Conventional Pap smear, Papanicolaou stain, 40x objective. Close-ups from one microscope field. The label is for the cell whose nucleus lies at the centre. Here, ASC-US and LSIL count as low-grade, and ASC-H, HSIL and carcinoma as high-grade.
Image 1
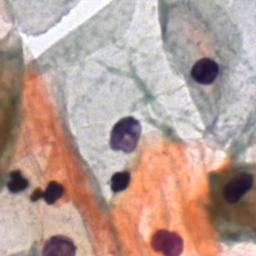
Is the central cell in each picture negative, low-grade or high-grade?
Classified as NILM.
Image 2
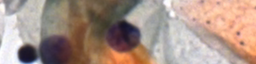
Seen here: NILM.
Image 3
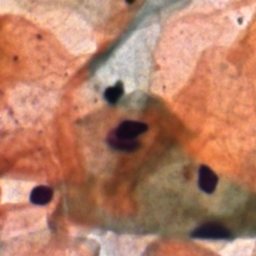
Classified as NILM.
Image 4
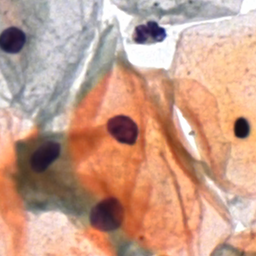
Classified as NILM.
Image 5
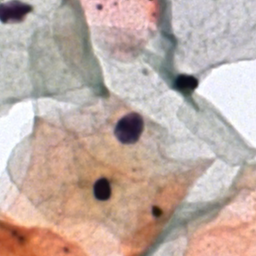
Read as NILM.
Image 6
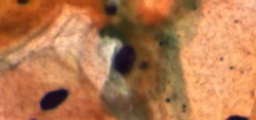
NILM.
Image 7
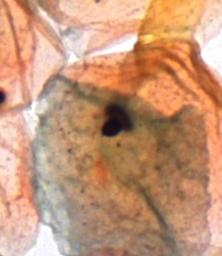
Interpretation: NILM.
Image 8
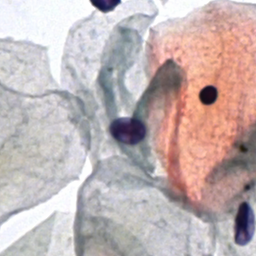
NILM.